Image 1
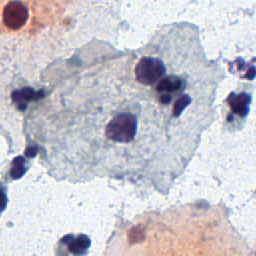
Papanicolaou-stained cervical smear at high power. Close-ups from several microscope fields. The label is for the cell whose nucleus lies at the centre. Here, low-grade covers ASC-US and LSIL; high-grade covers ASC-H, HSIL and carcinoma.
Interpretation: negative (NILM).
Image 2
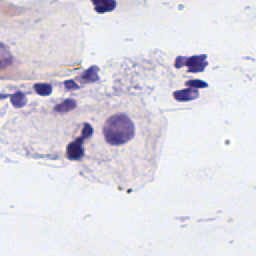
Negative (NILM).
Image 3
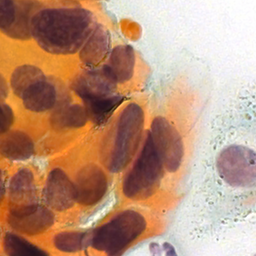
Read as high-grade squamous abnormality (ASC-H, HSIL or carcinoma).
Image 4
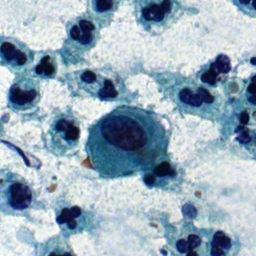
Interpretation: high-grade squamous abnormality (ASC-H, HSIL or carcinoma).